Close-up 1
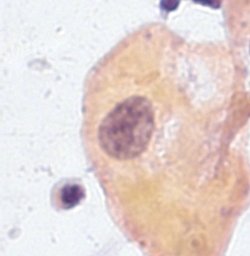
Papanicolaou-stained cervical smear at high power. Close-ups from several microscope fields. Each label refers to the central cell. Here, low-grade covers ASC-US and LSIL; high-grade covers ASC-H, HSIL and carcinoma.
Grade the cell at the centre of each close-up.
Atypical or low-grade squamous change (ASC-US or LSIL).
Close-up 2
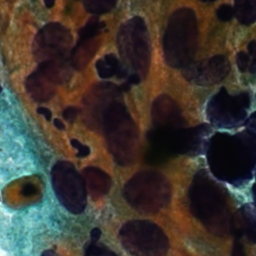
High-grade squamous abnormality (ASC-H, HSIL or carcinoma).
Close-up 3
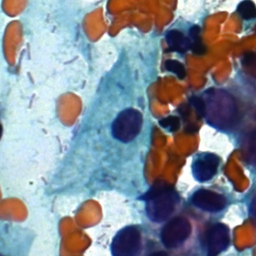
Interpretation: negative (NILM).
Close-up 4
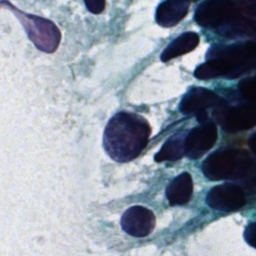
Classified as high-grade squamous abnormality (ASC-H, HSIL or carcinoma).
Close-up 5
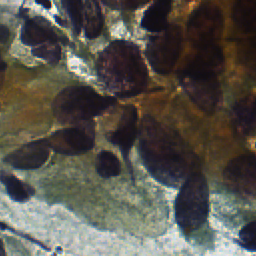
Classified as high-grade squamous abnormality (ASC-H, HSIL or carcinoma).
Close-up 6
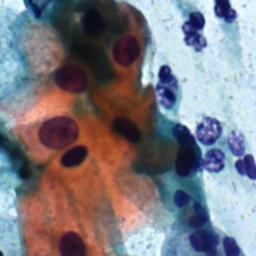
Interpretation: negative (NILM).